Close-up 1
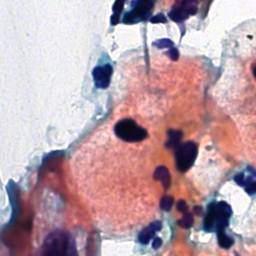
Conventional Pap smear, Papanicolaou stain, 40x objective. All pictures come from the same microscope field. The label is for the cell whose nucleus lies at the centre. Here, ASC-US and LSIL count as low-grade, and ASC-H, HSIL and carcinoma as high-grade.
{"grade": "NILM"}
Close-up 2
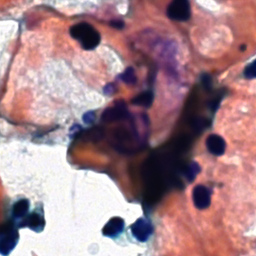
{"grade": "low-grade"}
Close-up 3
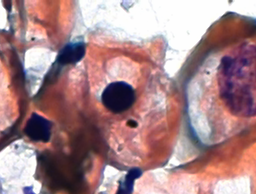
{"grade": "low-grade"}
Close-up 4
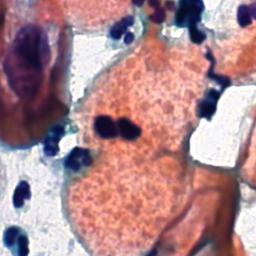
{"grade": "NILM"}